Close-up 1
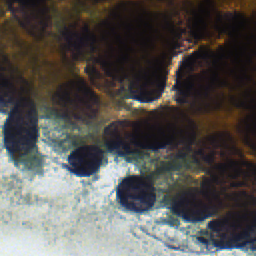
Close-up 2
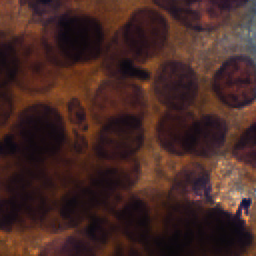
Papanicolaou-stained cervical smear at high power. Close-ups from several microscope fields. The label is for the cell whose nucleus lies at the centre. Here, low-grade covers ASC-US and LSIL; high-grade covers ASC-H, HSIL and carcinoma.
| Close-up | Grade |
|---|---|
| 1 | high-grade squamous abnormality (ASC-H, HSIL or carcinoma) |
| 2 | high-grade squamous abnormality (ASC-H, HSIL or carcinoma) |